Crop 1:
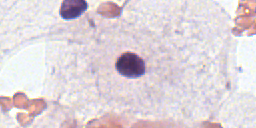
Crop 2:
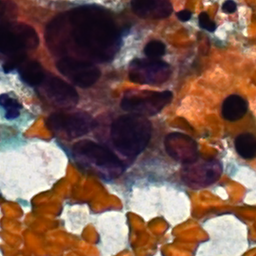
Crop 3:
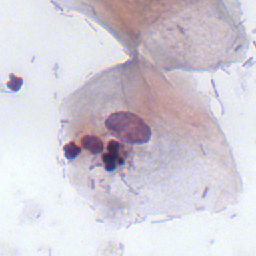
Cervical cytology (conventional smear), Papanicolaou stain.
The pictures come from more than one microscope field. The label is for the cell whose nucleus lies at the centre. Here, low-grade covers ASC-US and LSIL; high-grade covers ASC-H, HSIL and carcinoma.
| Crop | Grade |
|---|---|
| 1 | negative for intraepithelial lesion or malignancy (NILM) |
| 2 | high-grade (ASC-H or worse) |
| 3 | negative for intraepithelial lesion or malignancy (NILM) |